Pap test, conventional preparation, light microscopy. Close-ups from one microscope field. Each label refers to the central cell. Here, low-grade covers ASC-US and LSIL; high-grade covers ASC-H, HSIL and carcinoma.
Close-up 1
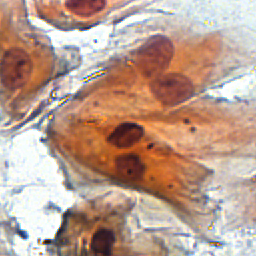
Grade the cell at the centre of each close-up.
Classified as negative (NILM).
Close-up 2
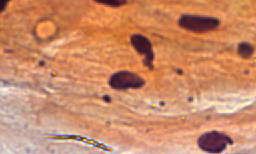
Read as negative (NILM).
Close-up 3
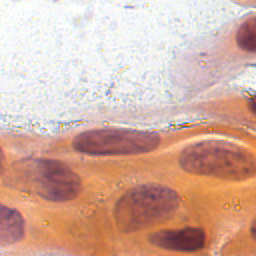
Interpretation: low-grade range, ASC-US to LSIL.
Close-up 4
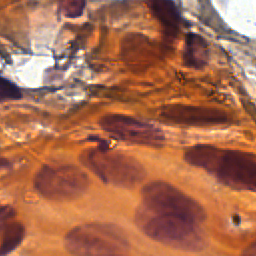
Seen here: low-grade range, ASC-US to LSIL.
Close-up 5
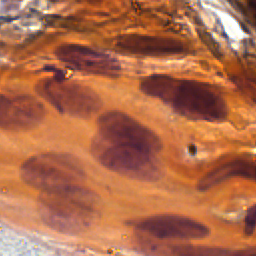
Classified as low-grade range, ASC-US to LSIL.
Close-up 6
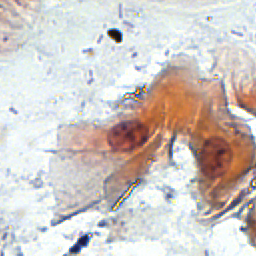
Read as negative (NILM).
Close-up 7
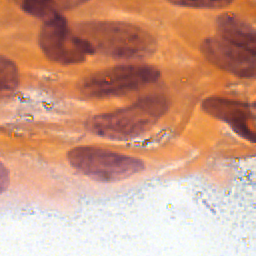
Seen here: low-grade range, ASC-US to LSIL.
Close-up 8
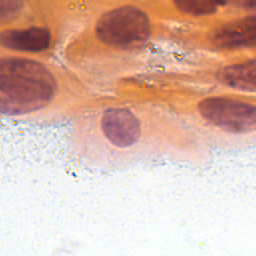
Read as negative (NILM).